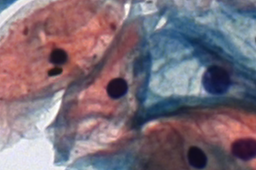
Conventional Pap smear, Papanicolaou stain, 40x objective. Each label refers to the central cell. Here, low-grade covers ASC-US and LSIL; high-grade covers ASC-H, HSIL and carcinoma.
NILM.